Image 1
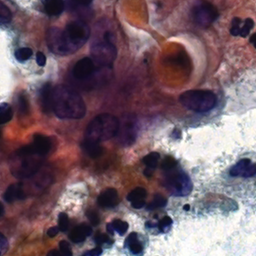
Papanicolaou-stained cervical smear at high power.
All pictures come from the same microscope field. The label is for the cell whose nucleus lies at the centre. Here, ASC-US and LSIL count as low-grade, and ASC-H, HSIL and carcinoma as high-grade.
Grade: high-grade
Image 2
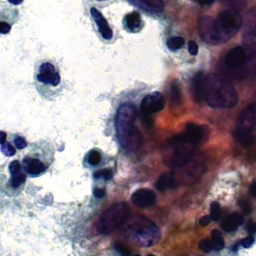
Grade: high-grade